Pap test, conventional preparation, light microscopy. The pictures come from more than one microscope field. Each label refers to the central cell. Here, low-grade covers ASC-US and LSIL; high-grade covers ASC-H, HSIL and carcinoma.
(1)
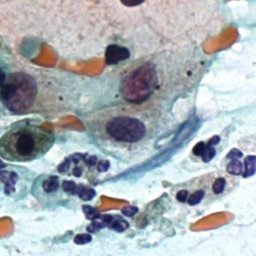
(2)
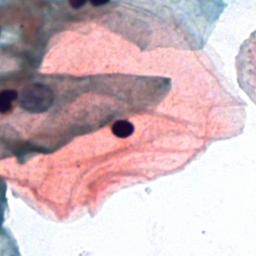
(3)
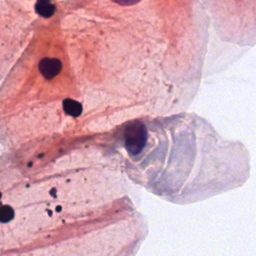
{"image_1": "NILM", "image_2": "NILM", "image_3": "NILM"}